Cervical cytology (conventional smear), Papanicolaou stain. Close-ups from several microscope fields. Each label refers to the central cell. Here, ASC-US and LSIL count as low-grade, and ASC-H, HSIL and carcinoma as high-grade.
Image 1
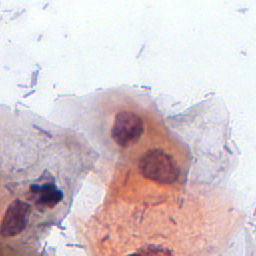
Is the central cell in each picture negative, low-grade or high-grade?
Interpretation: low-grade.
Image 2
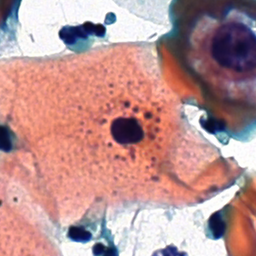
Negative (NILM).
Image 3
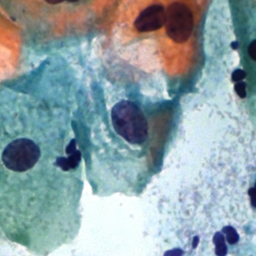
Seen here: negative (NILM).
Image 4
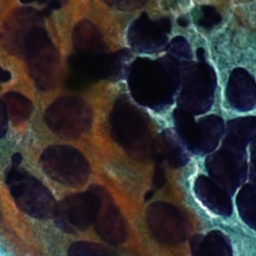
Classified as high-grade.
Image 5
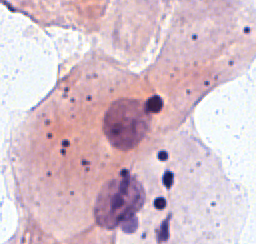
Interpretation: low-grade.
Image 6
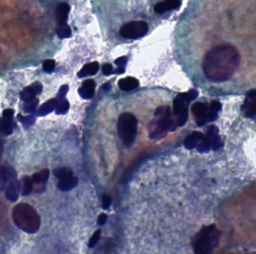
Classified as negative (NILM).